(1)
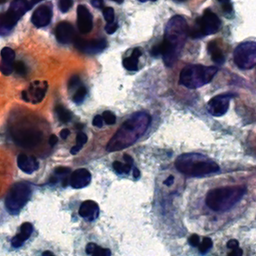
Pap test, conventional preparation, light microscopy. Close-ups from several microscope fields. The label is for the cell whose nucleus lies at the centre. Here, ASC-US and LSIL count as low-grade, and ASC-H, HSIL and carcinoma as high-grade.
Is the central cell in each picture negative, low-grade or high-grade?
Read as high-grade squamous abnormality (ASC-H, HSIL or carcinoma).
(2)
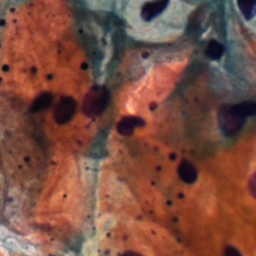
Interpretation: negative for intraepithelial lesion or malignancy (NILM).
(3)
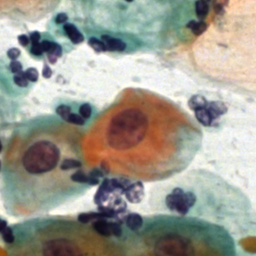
Negative for intraepithelial lesion or malignancy (NILM).
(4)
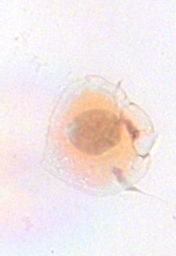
Seen here: high-grade squamous abnormality (ASC-H, HSIL or carcinoma).
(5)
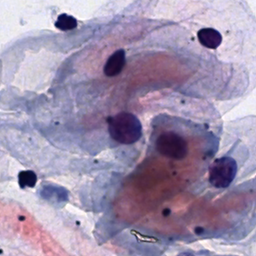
Classified as negative for intraepithelial lesion or malignancy (NILM).
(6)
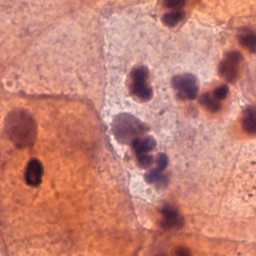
Interpretation: negative for intraepithelial lesion or malignancy (NILM).
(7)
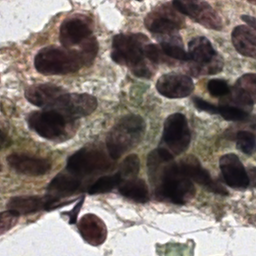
Interpretation: high-grade squamous abnormality (ASC-H, HSIL or carcinoma).
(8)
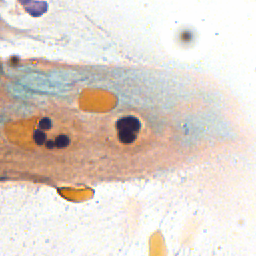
Classified as negative for intraepithelial lesion or malignancy (NILM).